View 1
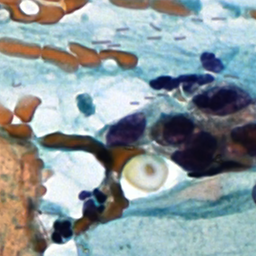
Pap test, conventional preparation, light microscopy.
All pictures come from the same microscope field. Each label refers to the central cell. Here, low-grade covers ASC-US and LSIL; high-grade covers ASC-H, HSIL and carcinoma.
{"grade": "high-grade"}
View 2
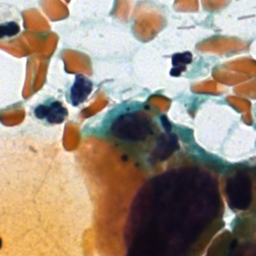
{"grade": "high-grade"}
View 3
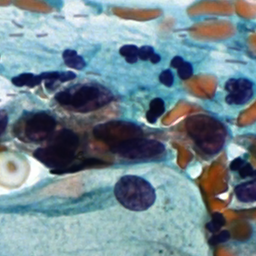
{"grade": "high-grade"}
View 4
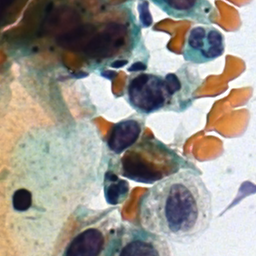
{"grade": "high-grade"}